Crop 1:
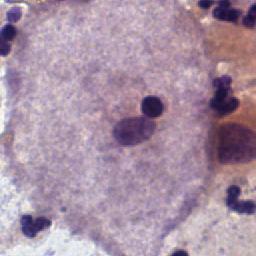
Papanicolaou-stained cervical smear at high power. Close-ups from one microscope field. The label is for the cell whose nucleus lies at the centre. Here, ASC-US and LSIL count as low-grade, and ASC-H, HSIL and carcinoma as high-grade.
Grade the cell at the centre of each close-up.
Seen here: NILM.
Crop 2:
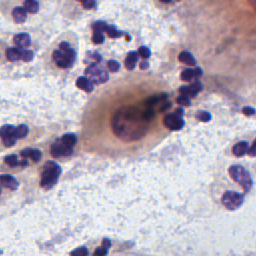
Read as NILM.
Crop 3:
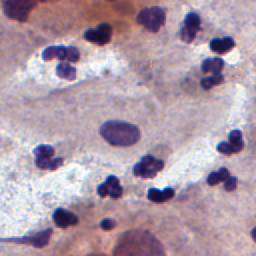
NILM.
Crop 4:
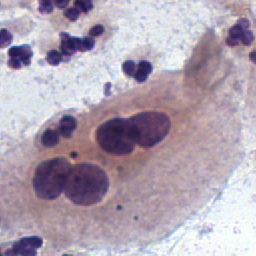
Atypical or low-grade squamous change (ASC-US or LSIL).
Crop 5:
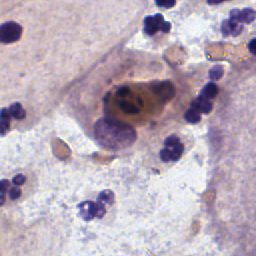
Interpretation: NILM.
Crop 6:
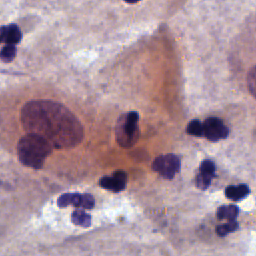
Read as NILM.
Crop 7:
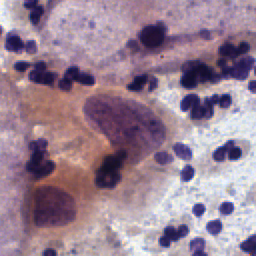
Read as atypical or low-grade squamous change (ASC-US or LSIL).
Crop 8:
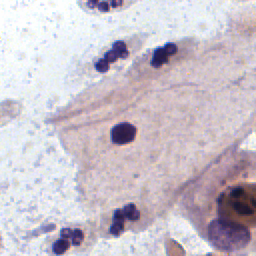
NILM.